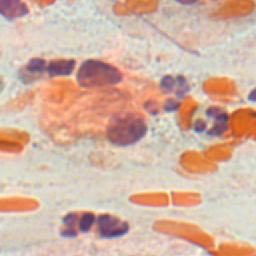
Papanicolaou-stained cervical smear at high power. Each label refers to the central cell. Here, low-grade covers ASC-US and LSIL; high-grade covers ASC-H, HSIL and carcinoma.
Interpretation: negative (NILM).